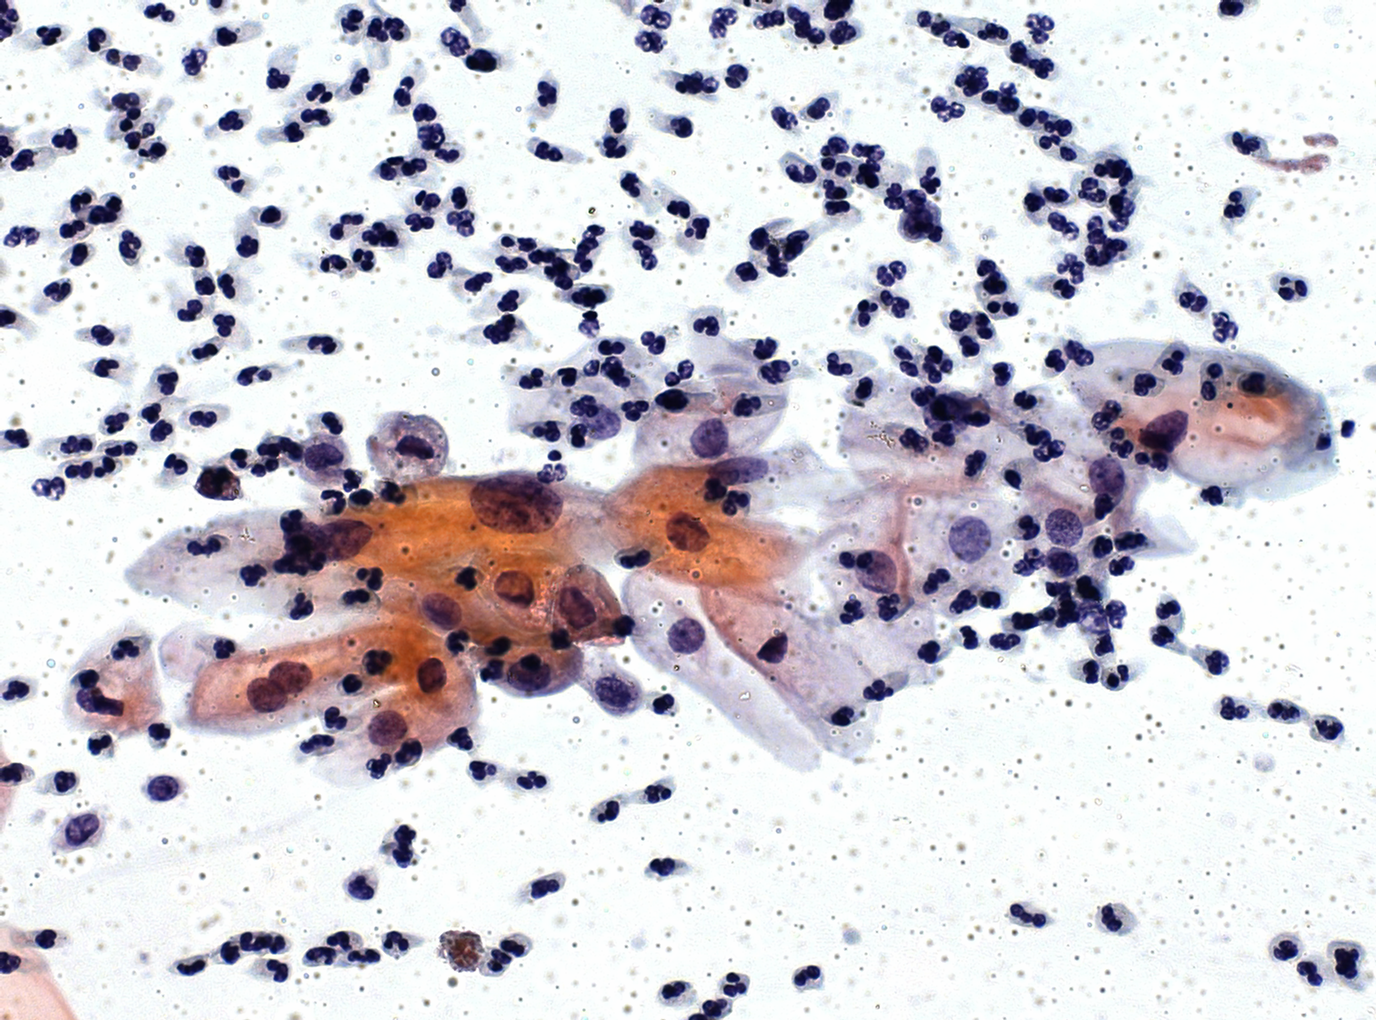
Conventional Pap smear, Papanicolaou stain, 40x objective.
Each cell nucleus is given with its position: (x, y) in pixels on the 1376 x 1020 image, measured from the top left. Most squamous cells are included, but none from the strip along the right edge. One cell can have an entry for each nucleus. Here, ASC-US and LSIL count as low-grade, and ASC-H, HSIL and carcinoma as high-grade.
Low-grade: (518, 509); (320, 538); (342, 538); (585, 613); (297, 675); (267, 693)
Negative for intraepithelial lesion or malignancy (NILM): (598, 415); (1170, 427); (699, 442); (412, 446); (324, 457); (1114, 463); (734, 468); (694, 528); (1060, 529); (980, 535); (1068, 562); (872, 572); (525, 587); (453, 621); (693, 632); (773, 652); (434, 673); (529, 673); (620, 693); (88, 697); (390, 718)
Most severe finding listed: atypical or low-grade squamous change (ASC-US or LSIL).